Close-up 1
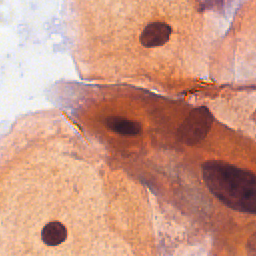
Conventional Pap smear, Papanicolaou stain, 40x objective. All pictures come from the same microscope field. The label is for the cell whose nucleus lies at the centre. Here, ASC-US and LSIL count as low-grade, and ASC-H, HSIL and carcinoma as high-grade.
Negative for intraepithelial lesion or malignancy (NILM).
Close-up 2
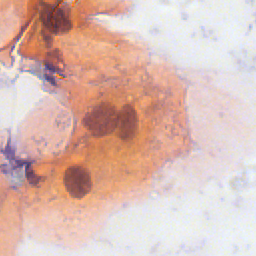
Negative for intraepithelial lesion or malignancy (NILM).